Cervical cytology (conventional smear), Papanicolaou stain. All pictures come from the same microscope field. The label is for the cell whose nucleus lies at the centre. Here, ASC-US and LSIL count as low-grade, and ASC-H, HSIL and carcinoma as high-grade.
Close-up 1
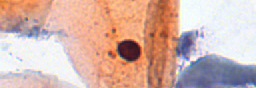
Classified as negative for intraepithelial lesion or malignancy (NILM).
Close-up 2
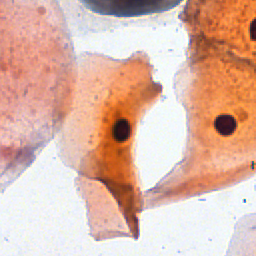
Read as negative for intraepithelial lesion or malignancy (NILM).
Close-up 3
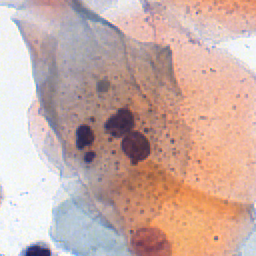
Classified as negative for intraepithelial lesion or malignancy (NILM).
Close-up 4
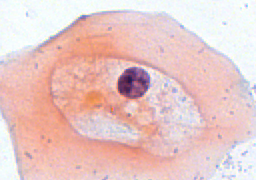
Seen here: low-grade range, ASC-US to LSIL.
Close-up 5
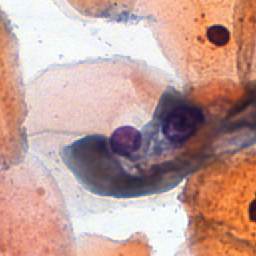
Negative for intraepithelial lesion or malignancy (NILM).
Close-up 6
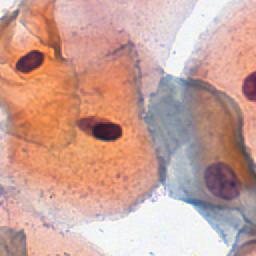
Read as negative for intraepithelial lesion or malignancy (NILM).